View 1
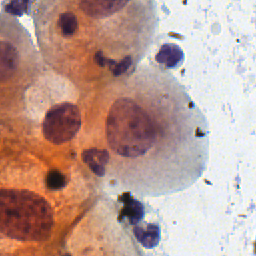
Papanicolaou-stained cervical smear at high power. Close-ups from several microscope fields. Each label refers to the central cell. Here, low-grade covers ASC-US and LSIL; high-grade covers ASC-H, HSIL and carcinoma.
Low-grade range, ASC-US to LSIL.
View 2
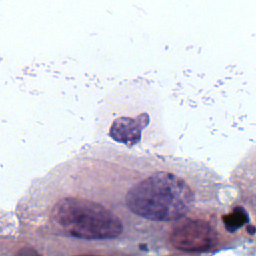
Classified as NILM.
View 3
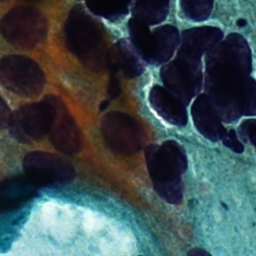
High-grade.